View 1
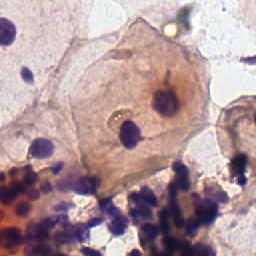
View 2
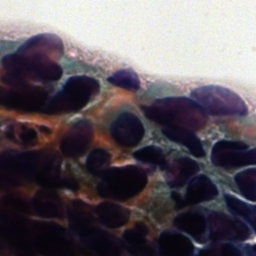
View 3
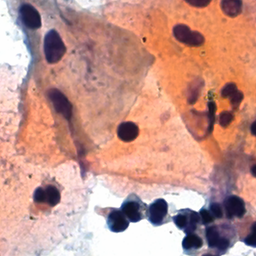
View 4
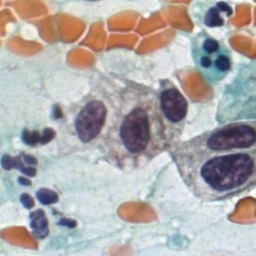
Conventional Pap smear, Papanicolaou stain, 40x objective.
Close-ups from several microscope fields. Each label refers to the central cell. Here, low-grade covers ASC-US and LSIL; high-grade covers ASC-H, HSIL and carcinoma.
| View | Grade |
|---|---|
| 1 | negative for intraepithelial lesion or malignancy (NILM) |
| 2 | high-grade |
| 3 | negative for intraepithelial lesion or malignancy (NILM) |
| 4 | high-grade |